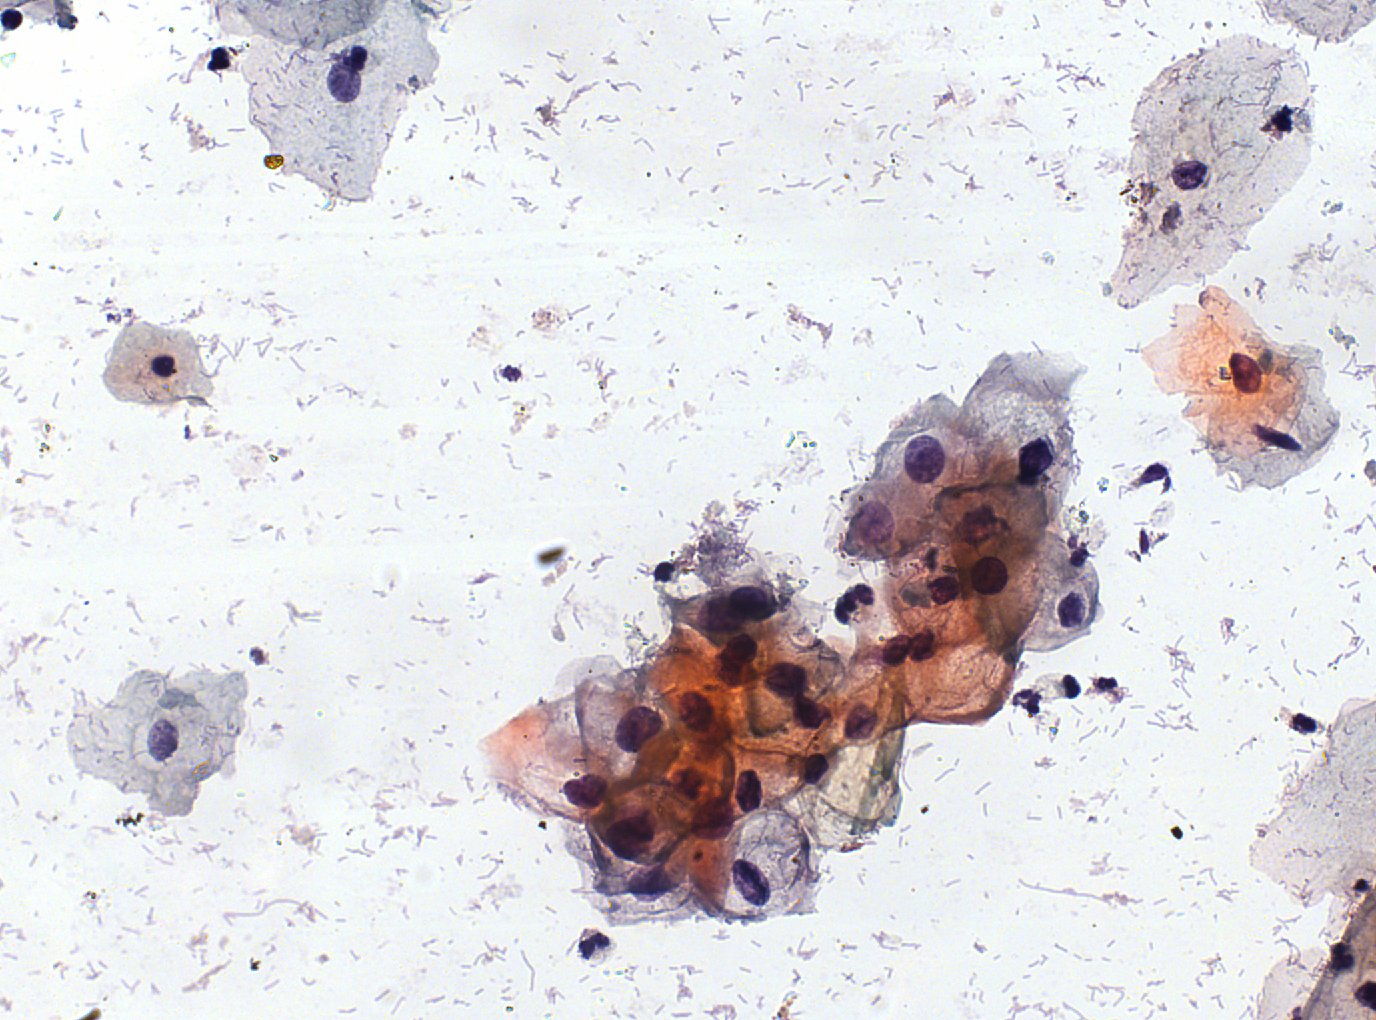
Papanicolaou-stained cervical smear at high power.
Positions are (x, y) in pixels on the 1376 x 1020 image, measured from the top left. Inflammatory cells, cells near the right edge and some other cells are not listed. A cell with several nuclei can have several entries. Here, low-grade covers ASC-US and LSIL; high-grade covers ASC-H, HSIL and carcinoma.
NILM at (344, 78)
NILM at (1195, 180)
NILM at (158, 364)
NILM at (1249, 373)
Low-grade at (1043, 452)
Low-grade at (924, 455)
Low-grade at (982, 517)
Low-grade at (880, 519)
Low-grade at (993, 567)
Low-grade at (952, 582)
Low-grade at (1075, 599)
Low-grade at (755, 601)
Low-grade at (729, 607)
Low-grade at (900, 642)
Low-grade at (923, 644)
Low-grade at (739, 649)
Low-grade at (734, 660)
Low-grade at (792, 677)
Low-grade at (700, 707)
Low-grade at (814, 712)
Low-grade at (640, 721)
Low-grade at (863, 721)
NILM at (162, 744)
Low-grade at (689, 779)
Low-grade at (745, 792)
Low-grade at (583, 794)
Low-grade at (714, 819)
Low-grade at (644, 825)
Low-grade at (657, 882)
Low-grade at (748, 889)
Listed nuclei by grade: 25 low-grade and 5 NILM.
Most severe finding listed: low-grade (ASC-US or LSIL).